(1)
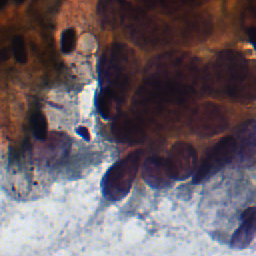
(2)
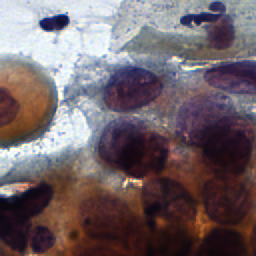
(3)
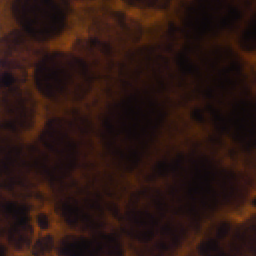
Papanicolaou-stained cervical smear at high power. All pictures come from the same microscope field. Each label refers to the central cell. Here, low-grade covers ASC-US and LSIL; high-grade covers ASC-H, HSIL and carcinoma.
Image 1: high-grade
Image 2: high-grade
Image 3: high-grade